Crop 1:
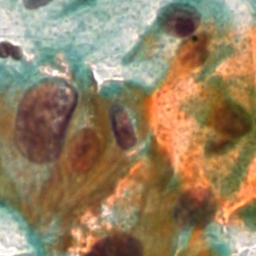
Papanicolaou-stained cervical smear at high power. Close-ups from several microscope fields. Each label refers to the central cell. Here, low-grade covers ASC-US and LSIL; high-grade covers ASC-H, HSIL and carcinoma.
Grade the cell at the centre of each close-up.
Interpretation: negative (NILM).
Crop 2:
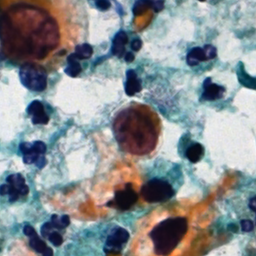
Interpretation: high-grade (ASC-H or worse).
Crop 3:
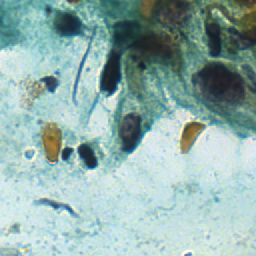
High-grade (ASC-H or worse).
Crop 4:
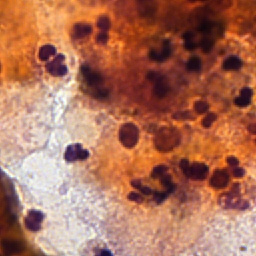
Read as negative (NILM).
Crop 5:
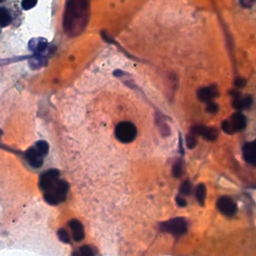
Classified as negative (NILM).
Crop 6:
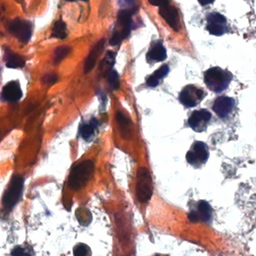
Classified as high-grade (ASC-H or worse).